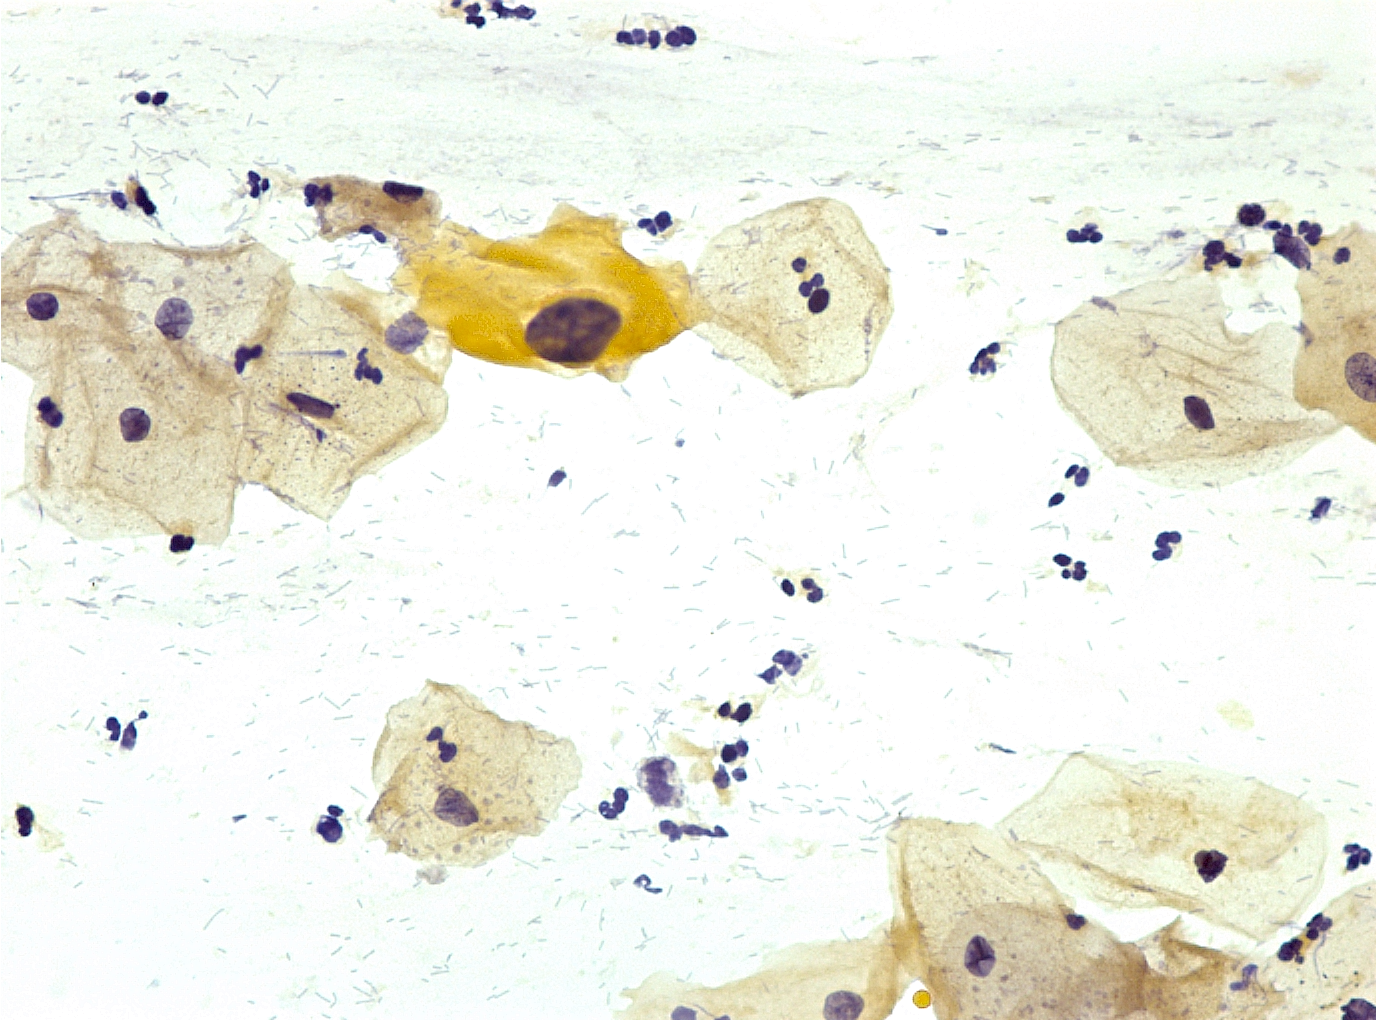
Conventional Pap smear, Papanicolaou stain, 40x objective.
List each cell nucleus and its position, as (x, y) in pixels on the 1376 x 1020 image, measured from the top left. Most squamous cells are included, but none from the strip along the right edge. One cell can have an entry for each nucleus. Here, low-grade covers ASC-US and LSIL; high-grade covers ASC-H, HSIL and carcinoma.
1. NILM: (729, 94)
2. NILM: (820, 296)
3. NILM: (42, 304)
4. NILM: (174, 318)
5. Low-grade: (572, 327)
6. NILM: (416, 332)
7. NILM: (311, 404)
8. NILM: (1203, 416)
9. NILM: (136, 427)
10. NILM: (450, 808)
11. NILM: (1204, 862)
12. NILM: (540, 902)
13. NILM: (976, 956)
14. NILM: (843, 1008)
Highest grade among these cells: low-grade range, ASC-US to LSIL.